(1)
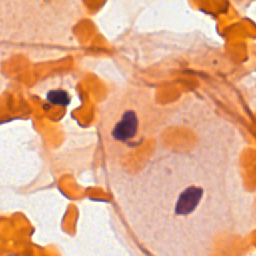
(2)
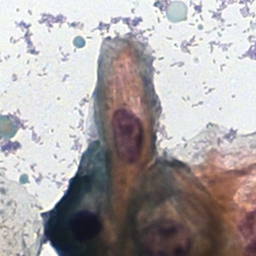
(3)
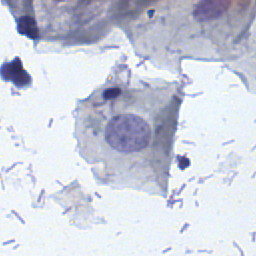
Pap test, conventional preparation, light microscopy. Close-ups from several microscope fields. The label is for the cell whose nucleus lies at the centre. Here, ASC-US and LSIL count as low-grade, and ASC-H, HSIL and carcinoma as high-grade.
Image 1: negative (NILM)
Image 2: low-grade
Image 3: negative (NILM)